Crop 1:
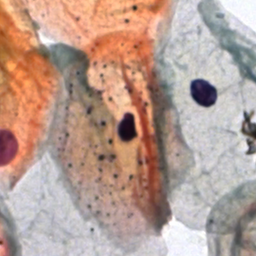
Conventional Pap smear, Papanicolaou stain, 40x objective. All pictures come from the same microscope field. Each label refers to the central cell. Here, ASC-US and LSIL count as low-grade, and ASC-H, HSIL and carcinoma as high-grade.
Interpretation: negative (NILM).
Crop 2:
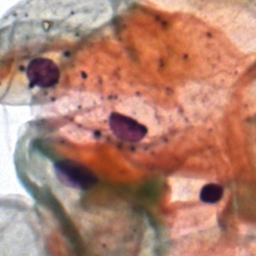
Negative (NILM).
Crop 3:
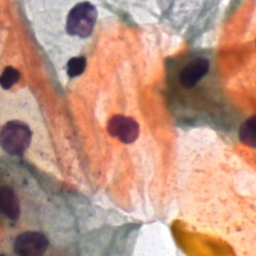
Interpretation: negative (NILM).
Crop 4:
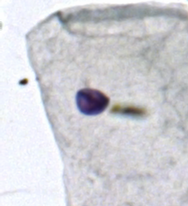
Classified as negative (NILM).
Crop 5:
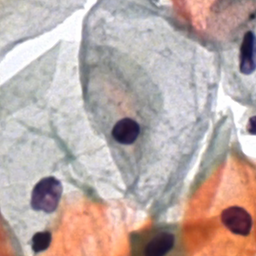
Read as negative (NILM).